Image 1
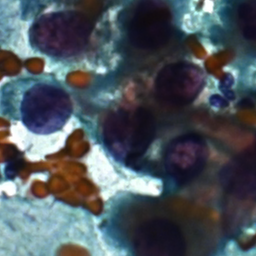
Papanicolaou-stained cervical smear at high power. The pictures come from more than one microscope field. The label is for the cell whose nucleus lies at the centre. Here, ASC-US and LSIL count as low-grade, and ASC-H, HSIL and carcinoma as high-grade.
Classified as high-grade (ASC-H or worse).
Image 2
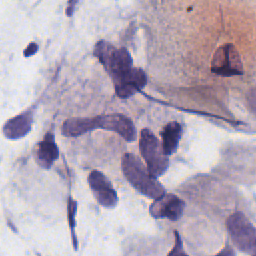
Interpretation: negative for intraepithelial lesion or malignancy (NILM).
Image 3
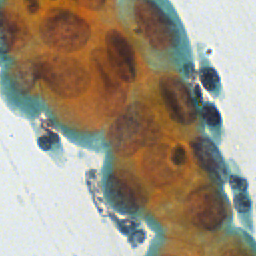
Interpretation: negative for intraepithelial lesion or malignancy (NILM).
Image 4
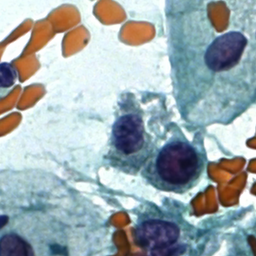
Interpretation: negative for intraepithelial lesion or malignancy (NILM).
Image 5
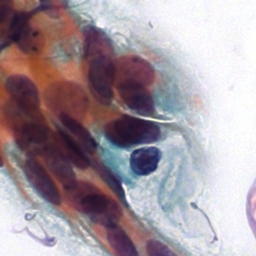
Interpretation: high-grade (ASC-H or worse).
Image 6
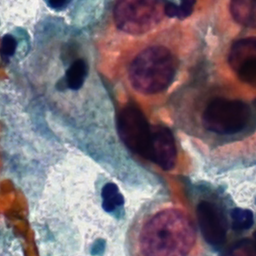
Classified as high-grade (ASC-H or worse).